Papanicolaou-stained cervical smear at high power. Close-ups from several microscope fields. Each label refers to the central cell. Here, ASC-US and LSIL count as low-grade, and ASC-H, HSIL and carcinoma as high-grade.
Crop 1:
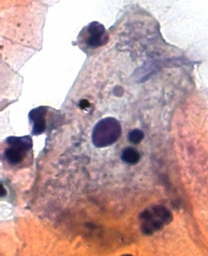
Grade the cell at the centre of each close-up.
Read as negative (NILM).
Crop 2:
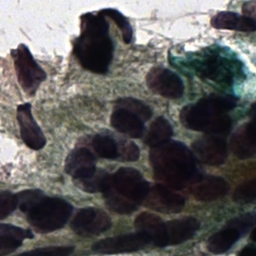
Interpretation: high-grade squamous abnormality (ASC-H, HSIL or carcinoma).
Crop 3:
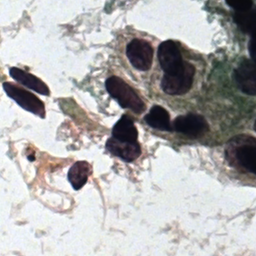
Read as high-grade squamous abnormality (ASC-H, HSIL or carcinoma).
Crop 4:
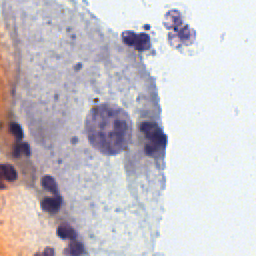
Classified as negative (NILM).
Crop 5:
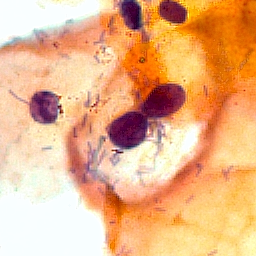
Seen here: atypical or low-grade squamous change (ASC-US or LSIL).